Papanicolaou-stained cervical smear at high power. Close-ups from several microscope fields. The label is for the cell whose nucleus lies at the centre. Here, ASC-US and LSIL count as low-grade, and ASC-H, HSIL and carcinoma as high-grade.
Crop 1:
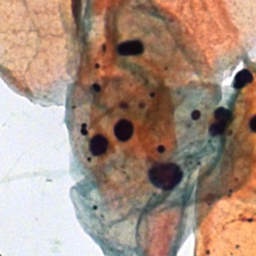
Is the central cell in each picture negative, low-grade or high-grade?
Interpretation: negative (NILM).
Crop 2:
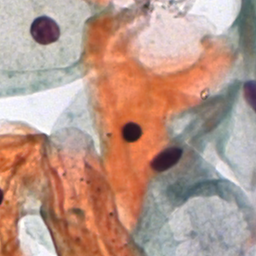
Negative (NILM).
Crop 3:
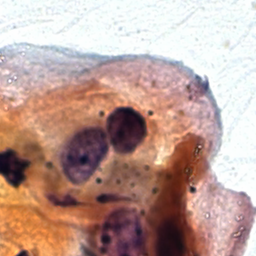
Classified as low-grade.
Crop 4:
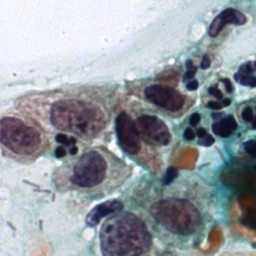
Read as high-grade range, ASC-H to squamous cell carcinoma.
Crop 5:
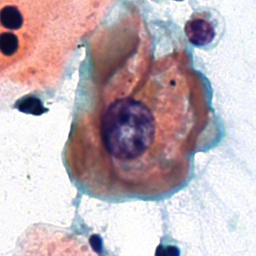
Read as low-grade.
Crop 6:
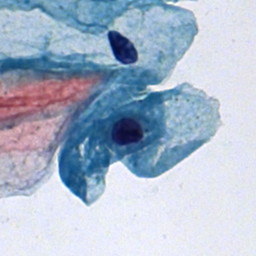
Read as negative (NILM).